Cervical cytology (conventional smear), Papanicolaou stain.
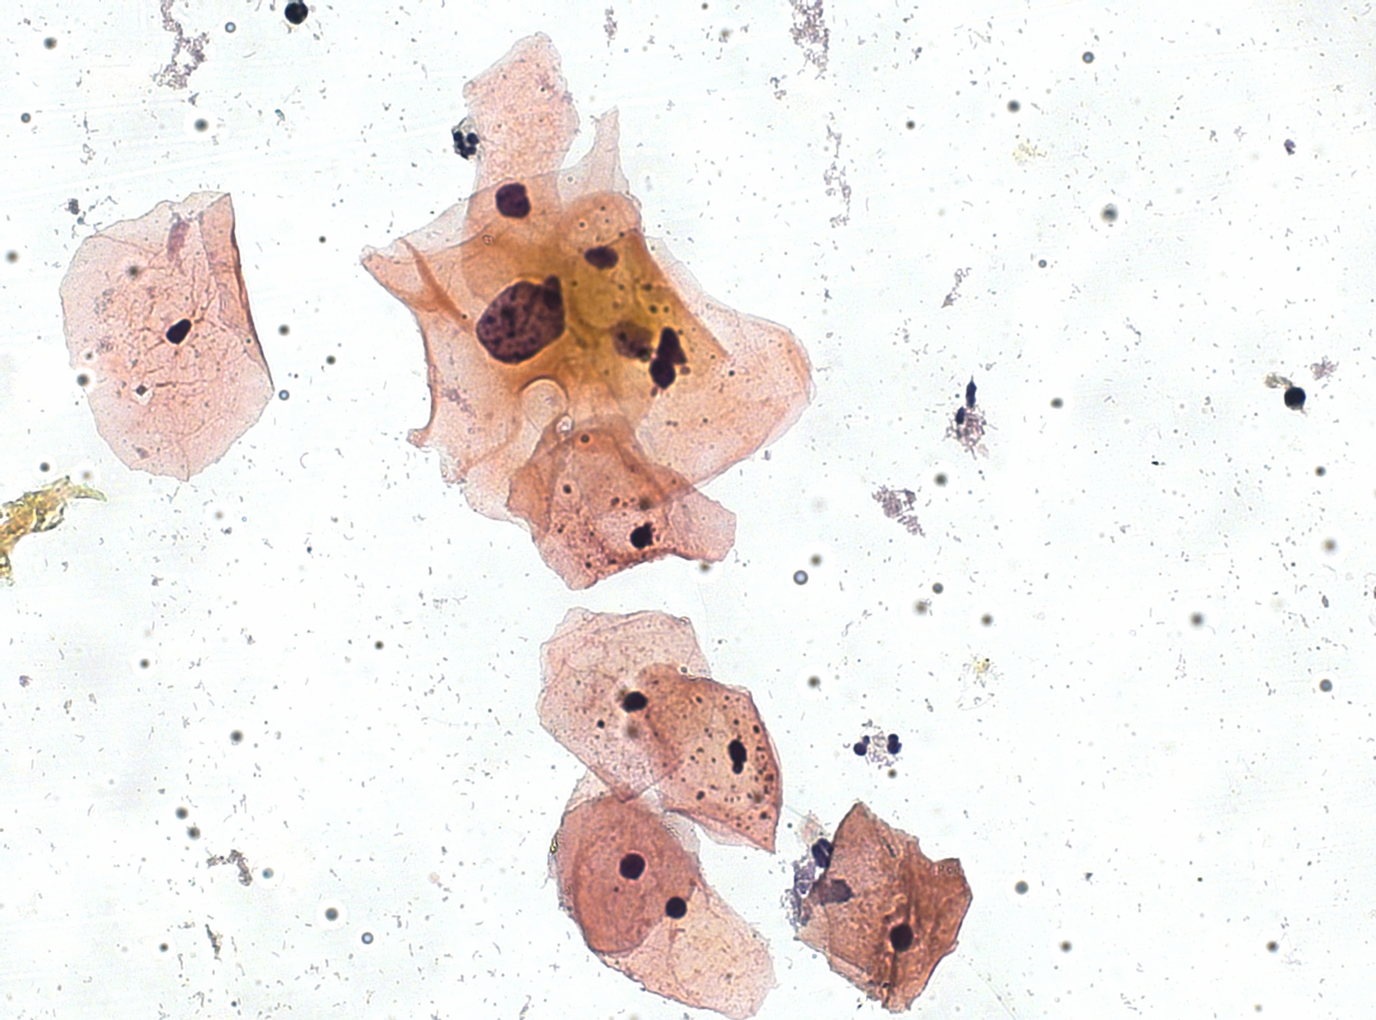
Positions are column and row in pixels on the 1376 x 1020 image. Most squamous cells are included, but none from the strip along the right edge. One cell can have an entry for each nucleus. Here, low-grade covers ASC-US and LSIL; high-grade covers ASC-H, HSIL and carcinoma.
Low-grade: column 516, row 199; column 604, row 256; column 526, row 316; column 635, row 336; column 678, row 340; column 659, row 371
Negative (NILM): column 183, row 330; column 645, row 536; column 630, row 701; column 742, row 750; column 632, row 863; column 679, row 906; column 903, row 938
Listed nuclei by grade: 7 NILM and 6 low-grade.
Highest grade among these cells: atypical or low-grade squamous change (ASC-US or LSIL).